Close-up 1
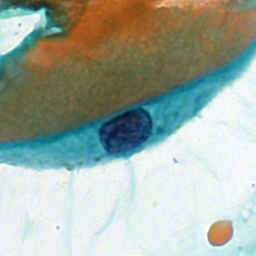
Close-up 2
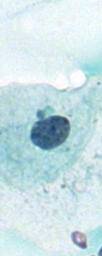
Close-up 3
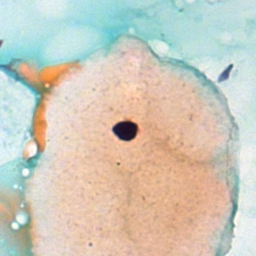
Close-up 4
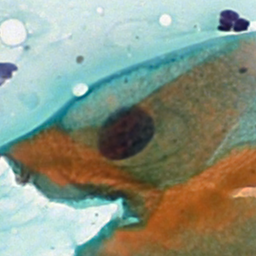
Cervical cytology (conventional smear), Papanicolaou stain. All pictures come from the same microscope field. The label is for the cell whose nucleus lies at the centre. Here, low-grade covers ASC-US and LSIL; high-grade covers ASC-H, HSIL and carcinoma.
Close-up 1: low-grade (ASC-US or LSIL)
Close-up 2: negative for intraepithelial lesion or malignancy (NILM)
Close-up 3: negative for intraepithelial lesion or malignancy (NILM)
Close-up 4: low-grade (ASC-US or LSIL)